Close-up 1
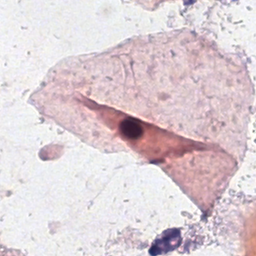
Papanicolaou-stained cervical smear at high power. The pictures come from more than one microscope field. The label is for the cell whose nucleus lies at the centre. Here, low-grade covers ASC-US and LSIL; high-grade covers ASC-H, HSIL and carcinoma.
Classified as negative (NILM).
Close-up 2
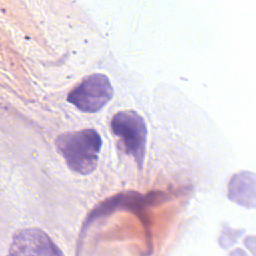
Read as low-grade range, ASC-US to LSIL.
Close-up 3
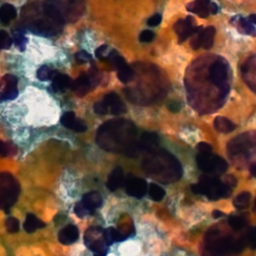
High-grade.